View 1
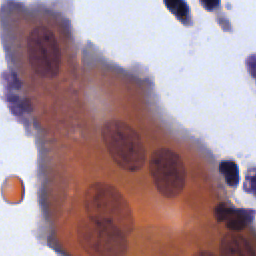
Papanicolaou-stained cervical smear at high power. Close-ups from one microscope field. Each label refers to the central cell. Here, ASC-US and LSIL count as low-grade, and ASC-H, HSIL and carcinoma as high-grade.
Low-grade (ASC-US or LSIL).
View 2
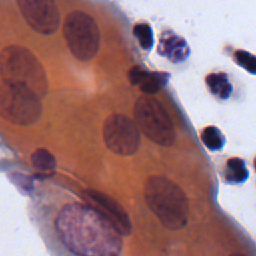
Interpretation: low-grade (ASC-US or LSIL).
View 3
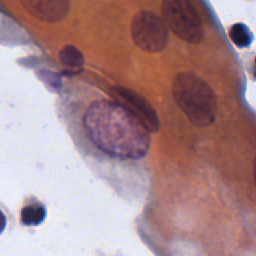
Read as low-grade (ASC-US or LSIL).